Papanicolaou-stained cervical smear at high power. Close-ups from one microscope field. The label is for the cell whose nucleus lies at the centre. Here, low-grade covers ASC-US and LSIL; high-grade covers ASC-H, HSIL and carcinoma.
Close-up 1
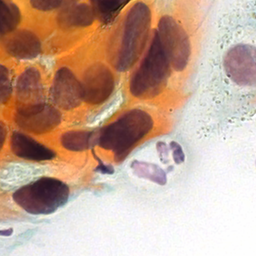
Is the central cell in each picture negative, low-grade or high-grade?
Classified as high-grade squamous abnormality (ASC-H, HSIL or carcinoma).
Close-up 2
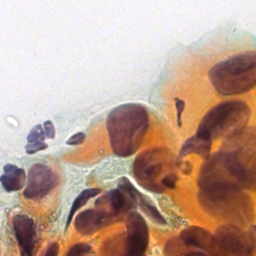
High-grade squamous abnormality (ASC-H, HSIL or carcinoma).
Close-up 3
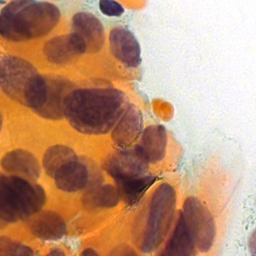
Seen here: high-grade squamous abnormality (ASC-H, HSIL or carcinoma).
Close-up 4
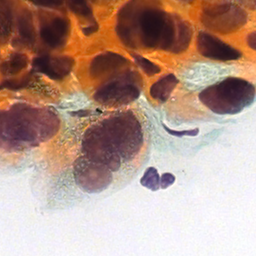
Classified as high-grade squamous abnormality (ASC-H, HSIL or carcinoma).
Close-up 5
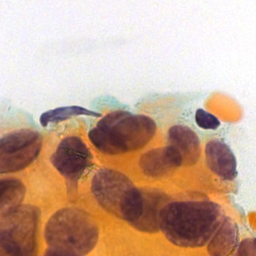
Interpretation: high-grade squamous abnormality (ASC-H, HSIL or carcinoma).
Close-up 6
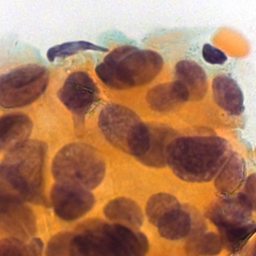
Read as high-grade squamous abnormality (ASC-H, HSIL or carcinoma).
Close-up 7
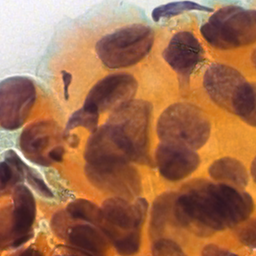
Classified as high-grade squamous abnormality (ASC-H, HSIL or carcinoma).
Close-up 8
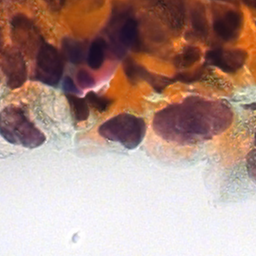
Classified as high-grade squamous abnormality (ASC-H, HSIL or carcinoma).